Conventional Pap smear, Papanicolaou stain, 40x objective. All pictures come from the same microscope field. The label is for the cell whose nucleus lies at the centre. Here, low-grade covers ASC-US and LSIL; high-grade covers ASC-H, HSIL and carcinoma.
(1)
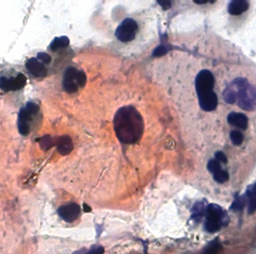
Interpretation: low-grade (ASC-US or LSIL).
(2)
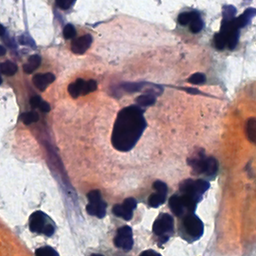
Interpretation: low-grade (ASC-US or LSIL).